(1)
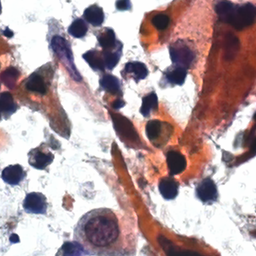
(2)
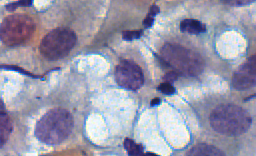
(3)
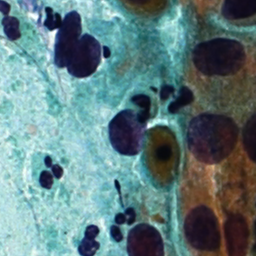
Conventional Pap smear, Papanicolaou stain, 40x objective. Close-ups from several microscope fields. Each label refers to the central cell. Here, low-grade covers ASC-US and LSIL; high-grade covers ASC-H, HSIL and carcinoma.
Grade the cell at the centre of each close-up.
Image 1: high-grade range, ASC-H to squamous cell carcinoma
Image 2: negative (NILM)
Image 3: high-grade range, ASC-H to squamous cell carcinoma